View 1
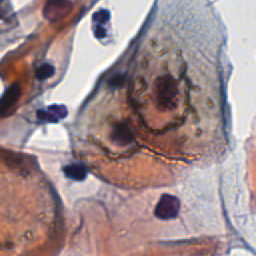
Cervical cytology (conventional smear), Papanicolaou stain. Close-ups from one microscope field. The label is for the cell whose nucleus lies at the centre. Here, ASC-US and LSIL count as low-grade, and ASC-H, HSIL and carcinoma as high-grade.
Grade: negative for intraepithelial lesion or malignancy (NILM)
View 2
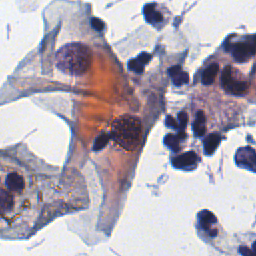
Grade: negative for intraepithelial lesion or malignancy (NILM)
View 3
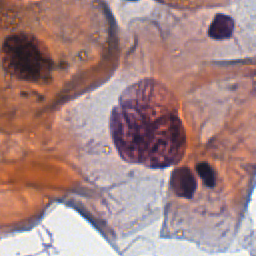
Grade: low-grade (ASC-US or LSIL)
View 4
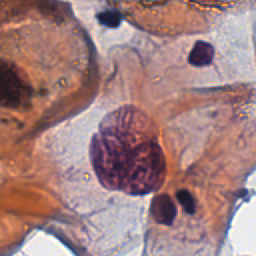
Grade: low-grade (ASC-US or LSIL)
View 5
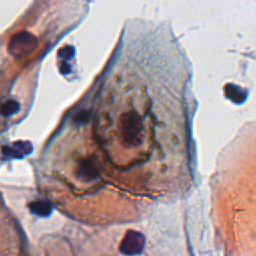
Grade: negative for intraepithelial lesion or malignancy (NILM)
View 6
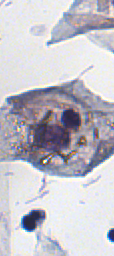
Grade: negative for intraepithelial lesion or malignancy (NILM)
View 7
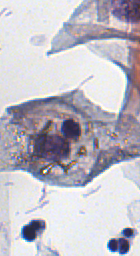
Grade: negative for intraepithelial lesion or malignancy (NILM)
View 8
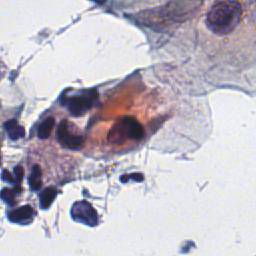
Grade: negative for intraepithelial lesion or malignancy (NILM)